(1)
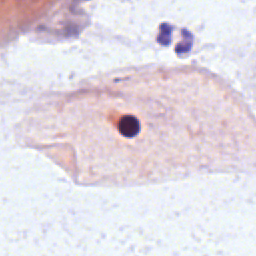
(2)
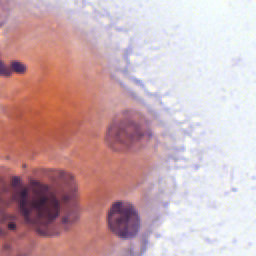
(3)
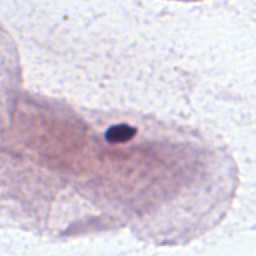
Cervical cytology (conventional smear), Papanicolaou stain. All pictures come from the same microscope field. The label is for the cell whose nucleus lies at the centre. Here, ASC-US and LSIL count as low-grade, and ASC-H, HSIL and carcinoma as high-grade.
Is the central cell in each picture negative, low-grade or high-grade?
Image 1: negative (NILM)
Image 2: low-grade (ASC-US or LSIL)
Image 3: negative (NILM)